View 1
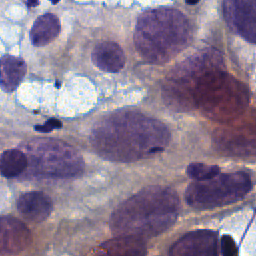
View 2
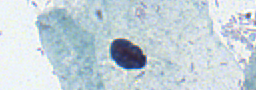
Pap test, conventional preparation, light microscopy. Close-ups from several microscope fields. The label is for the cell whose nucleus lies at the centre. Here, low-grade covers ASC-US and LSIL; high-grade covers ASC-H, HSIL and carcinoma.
View 1: high-grade
View 2: NILM